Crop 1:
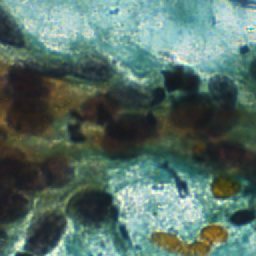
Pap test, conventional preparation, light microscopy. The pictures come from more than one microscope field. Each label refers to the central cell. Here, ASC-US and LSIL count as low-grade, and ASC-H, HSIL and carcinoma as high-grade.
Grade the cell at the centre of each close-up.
Read as high-grade (ASC-H or worse).
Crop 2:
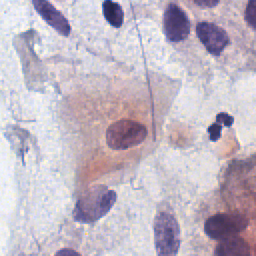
Read as negative for intraepithelial lesion or malignancy (NILM).
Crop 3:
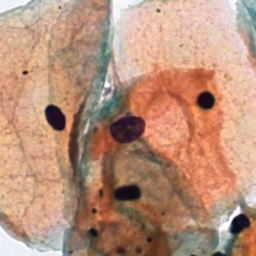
Interpretation: negative for intraepithelial lesion or malignancy (NILM).
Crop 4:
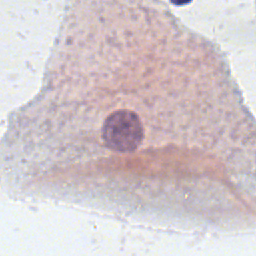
Read as negative for intraepithelial lesion or malignancy (NILM).